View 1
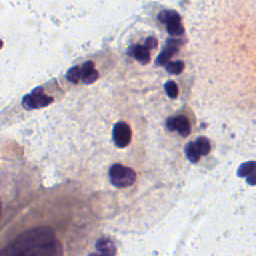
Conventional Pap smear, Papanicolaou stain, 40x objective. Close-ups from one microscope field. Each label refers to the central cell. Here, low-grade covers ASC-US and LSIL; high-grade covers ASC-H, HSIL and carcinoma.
Grade: NILM
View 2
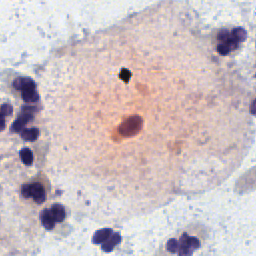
Grade: NILM
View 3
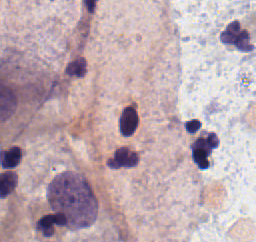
Grade: NILM